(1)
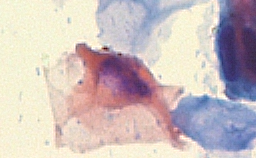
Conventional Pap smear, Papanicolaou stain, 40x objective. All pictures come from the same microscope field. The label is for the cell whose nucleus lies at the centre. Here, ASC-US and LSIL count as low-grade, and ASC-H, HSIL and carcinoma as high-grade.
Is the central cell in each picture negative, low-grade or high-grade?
Classified as low-grade.
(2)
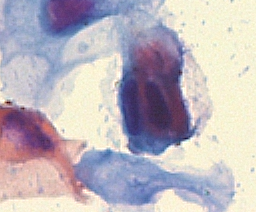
Read as low-grade.
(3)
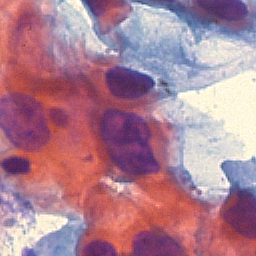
Low-grade.
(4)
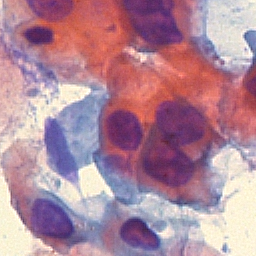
Classified as low-grade.
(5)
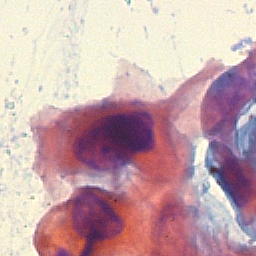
Read as low-grade.